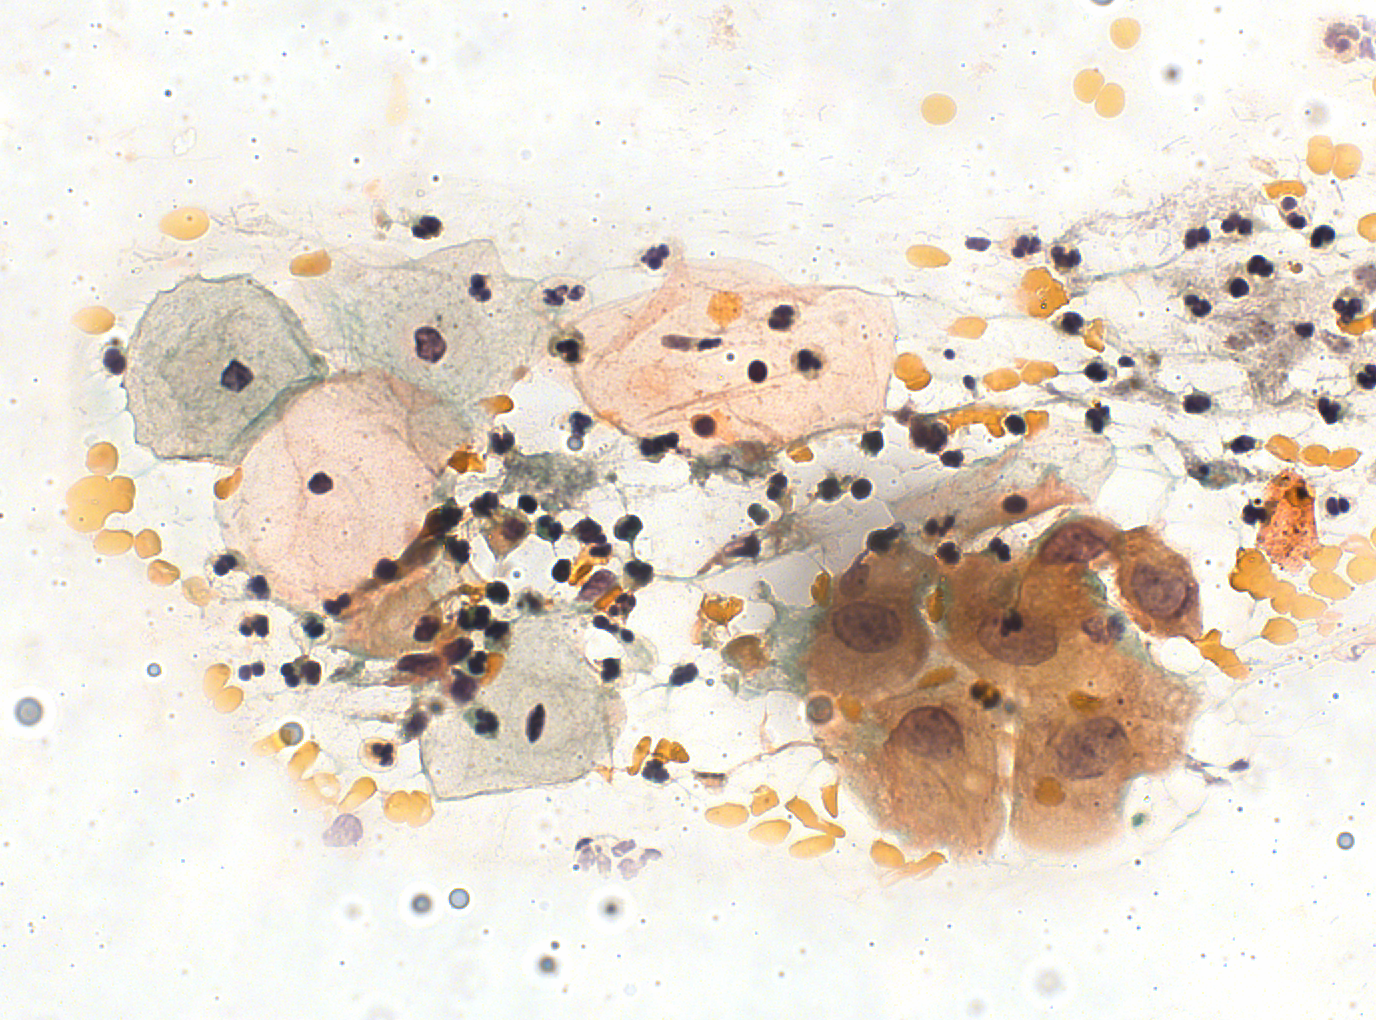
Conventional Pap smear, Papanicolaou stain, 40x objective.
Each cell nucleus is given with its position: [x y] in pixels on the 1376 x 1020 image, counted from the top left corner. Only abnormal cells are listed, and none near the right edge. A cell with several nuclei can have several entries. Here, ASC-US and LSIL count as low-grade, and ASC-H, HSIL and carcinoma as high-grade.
- [1082 537]: low-grade
- [1157 589]: low-grade
- [869 626]: low-grade
- [1023 639]: low-grade
- [928 731]: low-grade
- [1103 744]: low-grade
Highest grade among these cells: low-grade range, ASC-US to LSIL.